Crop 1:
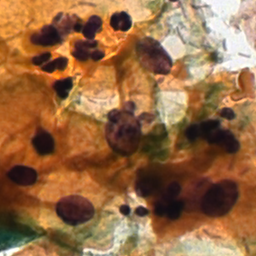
Papanicolaou-stained cervical smear at high power.
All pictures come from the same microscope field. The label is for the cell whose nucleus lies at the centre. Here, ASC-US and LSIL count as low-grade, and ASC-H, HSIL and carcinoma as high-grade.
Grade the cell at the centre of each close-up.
Interpretation: negative for intraepithelial lesion or malignancy (NILM).
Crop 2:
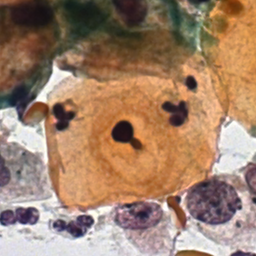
Classified as negative for intraepithelial lesion or malignancy (NILM).
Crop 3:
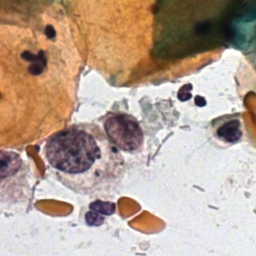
Interpretation: high-grade.
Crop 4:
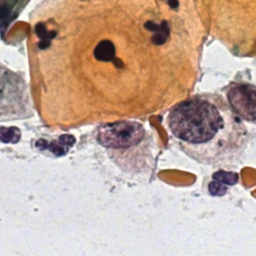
Classified as high-grade.
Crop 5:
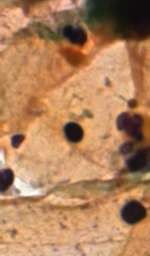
Classified as negative for intraepithelial lesion or malignancy (NILM).
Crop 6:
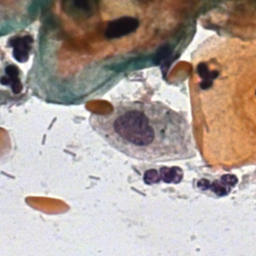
Seen here: high-grade.